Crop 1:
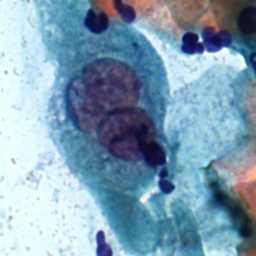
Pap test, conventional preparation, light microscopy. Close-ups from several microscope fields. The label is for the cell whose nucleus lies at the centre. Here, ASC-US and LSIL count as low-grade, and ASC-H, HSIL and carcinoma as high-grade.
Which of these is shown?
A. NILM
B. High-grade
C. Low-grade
C. Low-grade
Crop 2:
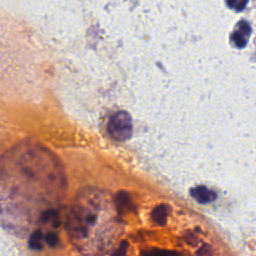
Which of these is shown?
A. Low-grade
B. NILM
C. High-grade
B. NILM
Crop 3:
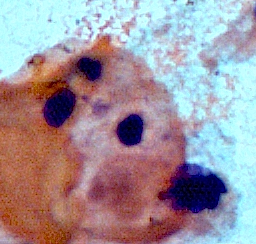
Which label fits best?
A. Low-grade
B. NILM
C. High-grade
A. Low-grade